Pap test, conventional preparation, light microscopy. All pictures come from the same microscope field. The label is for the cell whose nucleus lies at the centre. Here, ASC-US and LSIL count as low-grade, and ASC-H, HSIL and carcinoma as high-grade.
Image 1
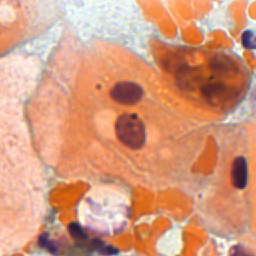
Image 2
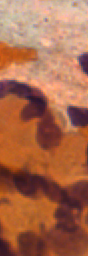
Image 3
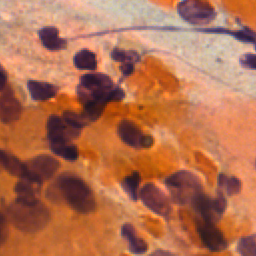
Image 1: negative (NILM)
Image 2: negative (NILM)
Image 3: negative (NILM)